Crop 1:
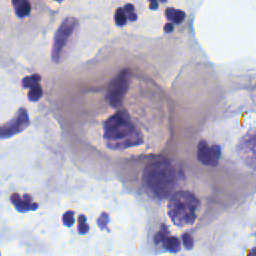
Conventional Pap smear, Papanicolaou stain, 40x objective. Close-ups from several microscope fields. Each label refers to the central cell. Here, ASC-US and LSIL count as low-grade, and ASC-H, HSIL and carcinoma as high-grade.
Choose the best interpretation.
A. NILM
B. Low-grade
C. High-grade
B. Low-grade
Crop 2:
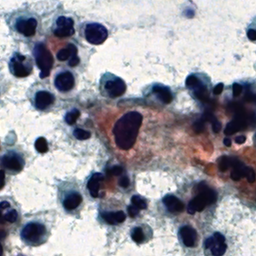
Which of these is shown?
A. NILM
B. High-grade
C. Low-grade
C. Low-grade
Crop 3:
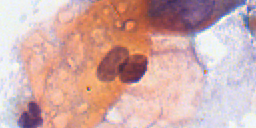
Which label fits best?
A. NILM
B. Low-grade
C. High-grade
A. NILM